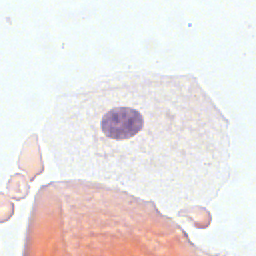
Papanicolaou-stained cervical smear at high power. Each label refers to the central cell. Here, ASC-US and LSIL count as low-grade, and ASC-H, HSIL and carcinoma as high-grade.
Classified as negative (NILM).